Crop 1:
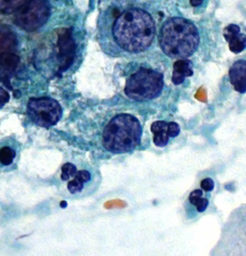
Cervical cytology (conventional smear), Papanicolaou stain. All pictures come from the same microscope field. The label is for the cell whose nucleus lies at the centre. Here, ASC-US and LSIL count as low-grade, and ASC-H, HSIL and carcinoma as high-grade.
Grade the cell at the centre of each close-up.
High-grade (ASC-H or worse).
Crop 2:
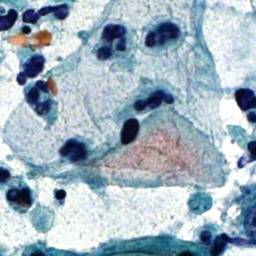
Seen here: NILM.
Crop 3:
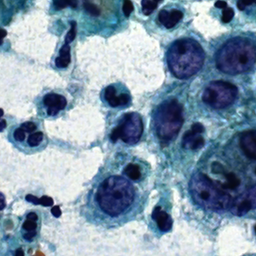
Seen here: high-grade (ASC-H or worse).
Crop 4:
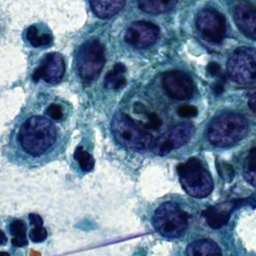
Seen here: high-grade (ASC-H or worse).
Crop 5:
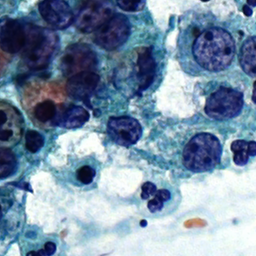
High-grade (ASC-H or worse).
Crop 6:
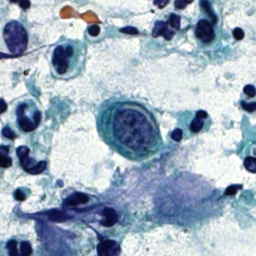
Read as high-grade (ASC-H or worse).